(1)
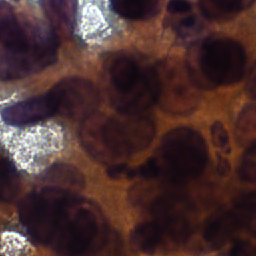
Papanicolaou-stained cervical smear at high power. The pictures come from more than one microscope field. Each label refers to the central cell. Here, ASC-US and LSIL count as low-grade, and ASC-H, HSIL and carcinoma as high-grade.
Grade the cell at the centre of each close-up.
High-grade.
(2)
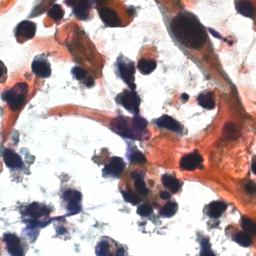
Interpretation: high-grade.
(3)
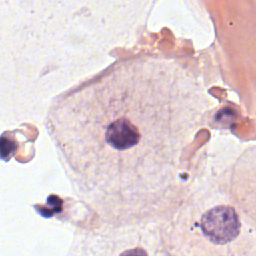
Classified as negative (NILM).
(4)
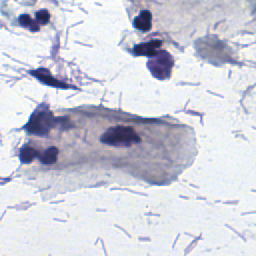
Negative (NILM).
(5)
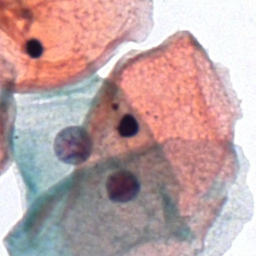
Seen here: negative (NILM).